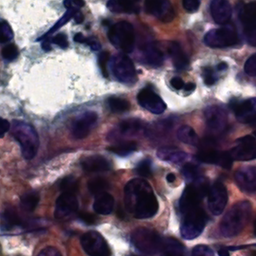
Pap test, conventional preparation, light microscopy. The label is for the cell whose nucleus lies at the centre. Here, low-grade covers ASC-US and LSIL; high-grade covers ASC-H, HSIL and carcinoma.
Interpretation: high-grade.